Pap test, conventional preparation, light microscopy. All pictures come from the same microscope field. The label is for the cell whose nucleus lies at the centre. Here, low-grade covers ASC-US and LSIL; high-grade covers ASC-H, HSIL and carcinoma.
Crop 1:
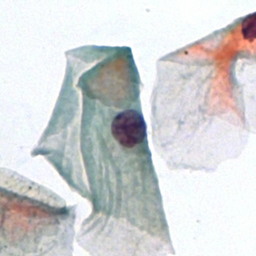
Grade: negative (NILM)
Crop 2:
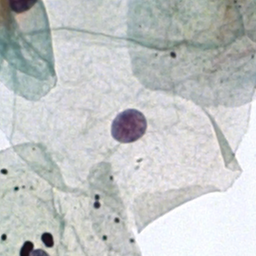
Grade: negative (NILM)
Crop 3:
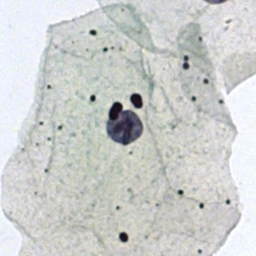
Grade: negative (NILM)
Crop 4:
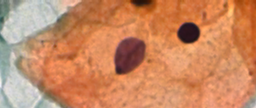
Grade: negative (NILM)
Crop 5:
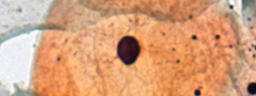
Grade: negative (NILM)
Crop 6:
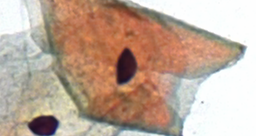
Grade: negative (NILM)
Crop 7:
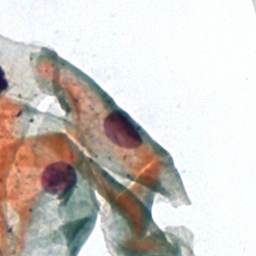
Grade: negative (NILM)